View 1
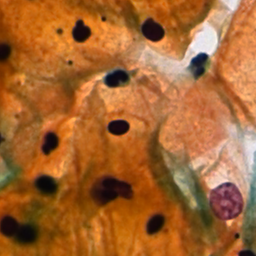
Cervical cytology (conventional smear), Papanicolaou stain.
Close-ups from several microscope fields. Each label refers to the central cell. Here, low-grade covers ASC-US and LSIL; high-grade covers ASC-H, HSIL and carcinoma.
Grade: negative (NILM)
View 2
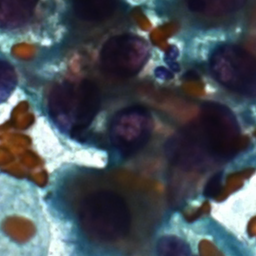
Grade: high-grade (ASC-H or worse)
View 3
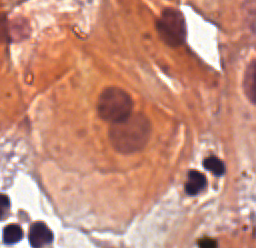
Grade: negative (NILM)
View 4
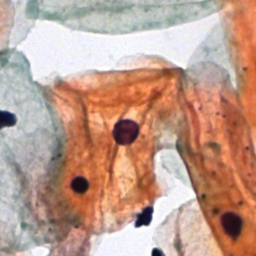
Grade: negative (NILM)